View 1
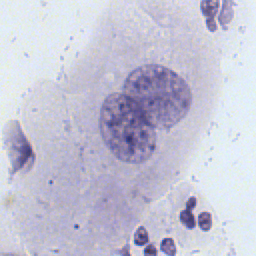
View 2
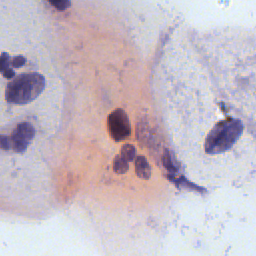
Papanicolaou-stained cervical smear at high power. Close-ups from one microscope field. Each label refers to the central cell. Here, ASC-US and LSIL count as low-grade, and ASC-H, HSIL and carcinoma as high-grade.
View 1: low-grade (ASC-US or LSIL)
View 2: negative for intraepithelial lesion or malignancy (NILM)